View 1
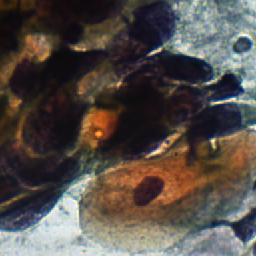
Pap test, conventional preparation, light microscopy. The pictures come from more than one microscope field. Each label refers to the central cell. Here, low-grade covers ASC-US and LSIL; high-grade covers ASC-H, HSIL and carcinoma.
Classified as high-grade squamous abnormality (ASC-H, HSIL or carcinoma).
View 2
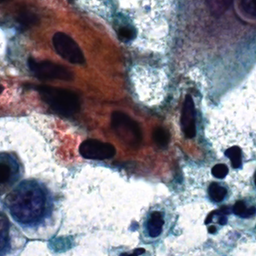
Seen here: high-grade squamous abnormality (ASC-H, HSIL or carcinoma).
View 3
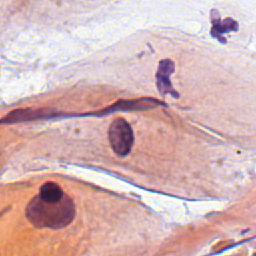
Read as negative (NILM).
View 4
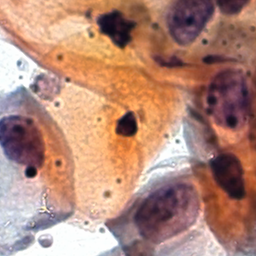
Negative (NILM).